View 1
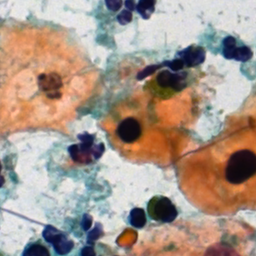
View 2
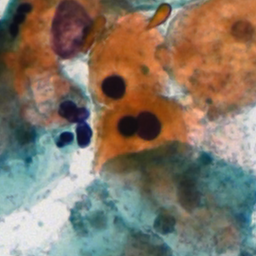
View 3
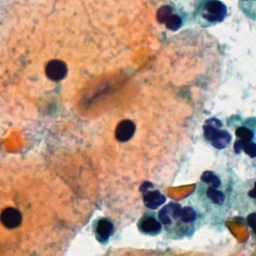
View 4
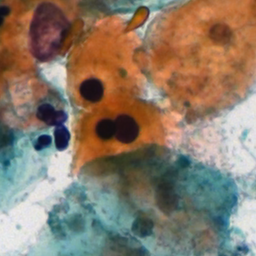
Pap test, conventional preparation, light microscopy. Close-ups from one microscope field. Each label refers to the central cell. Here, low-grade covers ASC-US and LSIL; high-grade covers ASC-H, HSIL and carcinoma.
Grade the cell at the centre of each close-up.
View 1: low-grade
View 2: low-grade
View 3: NILM
View 4: low-grade